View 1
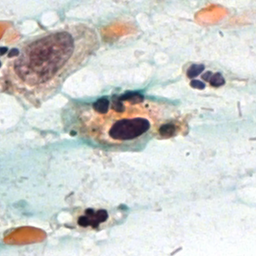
Conventional Pap smear, Papanicolaou stain, 40x objective.
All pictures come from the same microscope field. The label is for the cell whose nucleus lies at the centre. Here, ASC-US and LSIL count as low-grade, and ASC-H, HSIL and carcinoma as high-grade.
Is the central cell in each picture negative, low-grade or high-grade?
Low-grade.
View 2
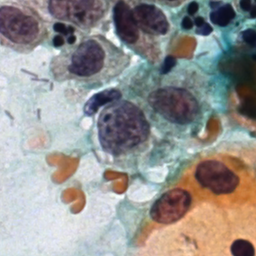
Classified as high-grade squamous abnormality (ASC-H, HSIL or carcinoma).
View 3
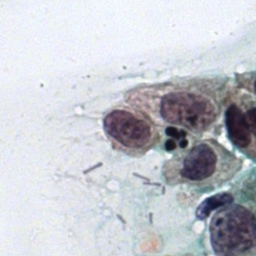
Classified as high-grade squamous abnormality (ASC-H, HSIL or carcinoma).
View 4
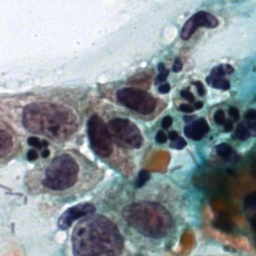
Classified as high-grade squamous abnormality (ASC-H, HSIL or carcinoma).
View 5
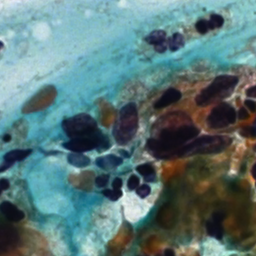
Interpretation: high-grade squamous abnormality (ASC-H, HSIL or carcinoma).